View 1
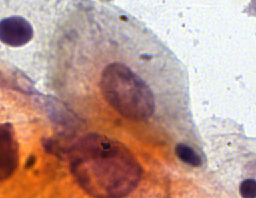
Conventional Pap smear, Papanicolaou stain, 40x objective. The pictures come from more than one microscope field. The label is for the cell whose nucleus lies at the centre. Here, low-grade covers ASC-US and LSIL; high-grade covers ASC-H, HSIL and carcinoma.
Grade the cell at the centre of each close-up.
Classified as low-grade.
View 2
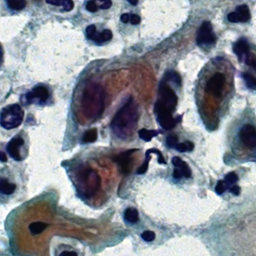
Classified as high-grade.
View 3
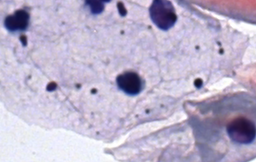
Interpretation: negative for intraepithelial lesion or malignancy (NILM).
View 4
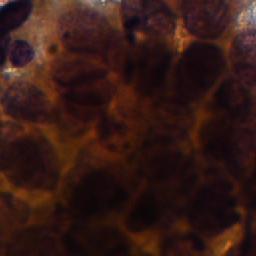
Seen here: high-grade.
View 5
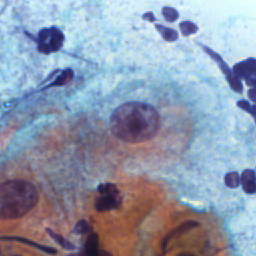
Negative for intraepithelial lesion or malignancy (NILM).